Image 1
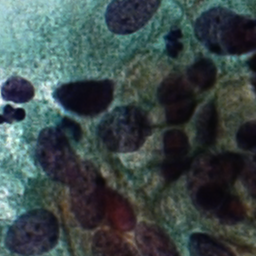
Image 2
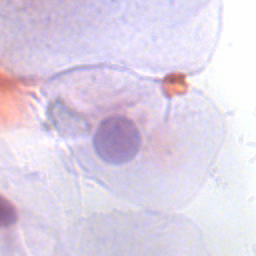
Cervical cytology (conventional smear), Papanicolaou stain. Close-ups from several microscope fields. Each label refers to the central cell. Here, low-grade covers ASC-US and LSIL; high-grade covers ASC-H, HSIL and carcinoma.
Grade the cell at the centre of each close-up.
Image 1: high-grade squamous abnormality (ASC-H, HSIL or carcinoma)
Image 2: negative (NILM)